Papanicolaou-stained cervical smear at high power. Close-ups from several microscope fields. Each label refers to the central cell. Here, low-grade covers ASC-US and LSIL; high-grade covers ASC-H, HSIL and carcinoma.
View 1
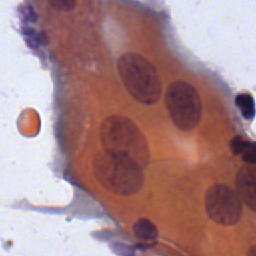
{"grade": "low-grade"}
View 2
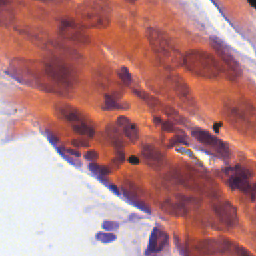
{"grade": "low-grade"}
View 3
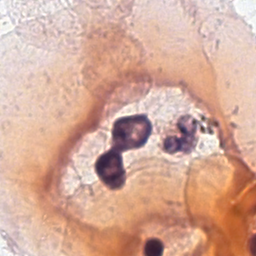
{"grade": "low-grade"}
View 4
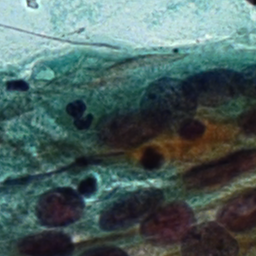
{"grade": "high-grade"}
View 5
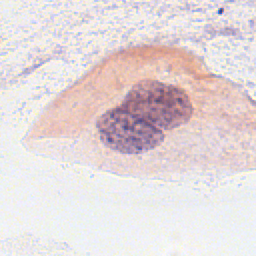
{"grade": "low-grade"}
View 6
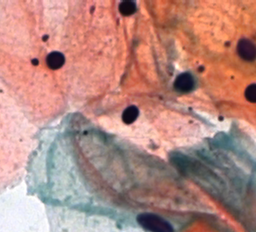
{"grade": "NILM"}
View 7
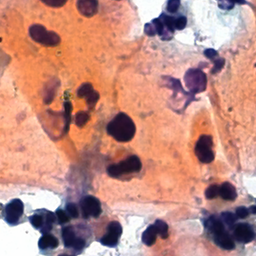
{"grade": "NILM"}
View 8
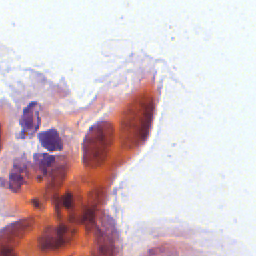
{"grade": "low-grade"}